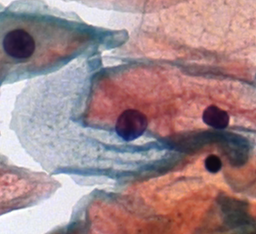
Pap test, conventional preparation, light microscopy.
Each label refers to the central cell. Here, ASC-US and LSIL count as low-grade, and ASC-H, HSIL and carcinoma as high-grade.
Grade: negative (NILM)